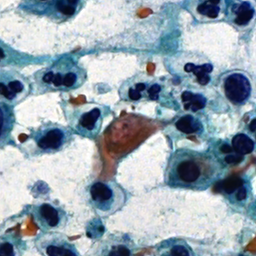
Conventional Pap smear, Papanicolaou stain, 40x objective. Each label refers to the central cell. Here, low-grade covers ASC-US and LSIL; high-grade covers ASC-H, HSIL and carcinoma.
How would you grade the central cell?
Read as high-grade range, ASC-H to squamous cell carcinoma.